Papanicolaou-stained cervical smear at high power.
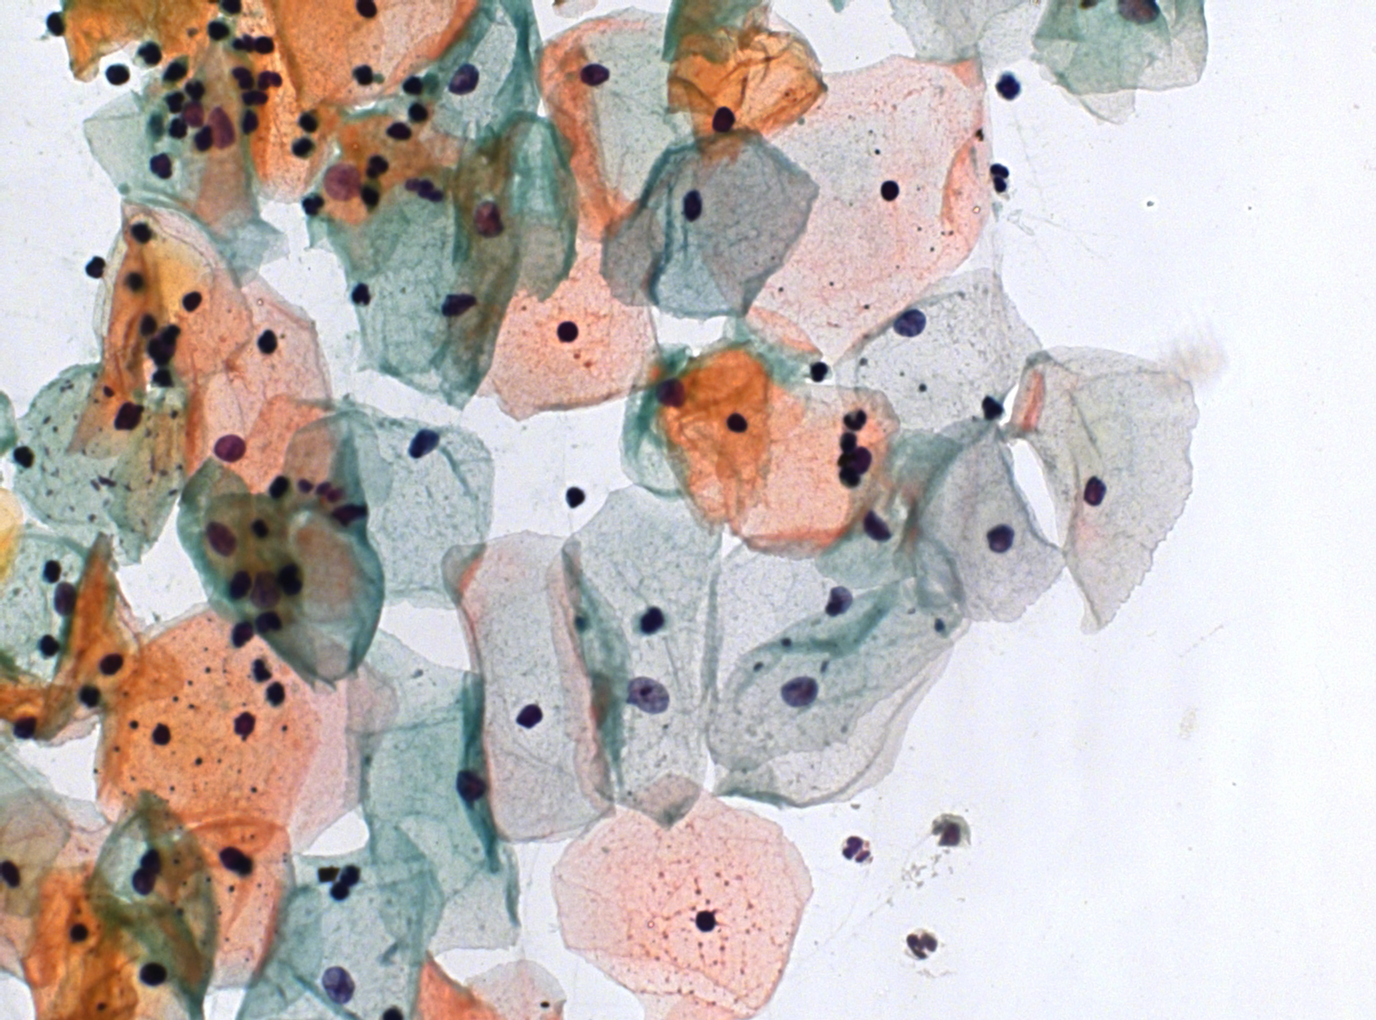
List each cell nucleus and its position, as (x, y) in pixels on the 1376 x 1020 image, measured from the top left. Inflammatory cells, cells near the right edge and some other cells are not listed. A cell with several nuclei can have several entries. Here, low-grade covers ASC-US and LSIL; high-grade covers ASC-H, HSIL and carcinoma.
Negative (NILM): (366, 5); (1143, 7); (596, 71); (464, 74); (193, 112); (725, 116); (225, 129); (343, 180); (891, 185); (692, 202); (487, 220); (456, 300); (915, 323); (568, 329); (270, 345); (670, 390); (127, 414); (738, 423); (428, 440); (236, 444); (1098, 492); (878, 525); (223, 530); (1004, 539); (262, 586); (845, 600); (70, 601); (116, 660); (808, 693); (645, 694); (526, 713); (161, 732); (469, 788); (152, 858); (237, 860); (10, 870); (145, 880); (339, 891); (710, 918); (82, 929); (151, 973); (337, 983)
Most severe finding listed: negative for intraepithelial lesion or malignancy (NILM).